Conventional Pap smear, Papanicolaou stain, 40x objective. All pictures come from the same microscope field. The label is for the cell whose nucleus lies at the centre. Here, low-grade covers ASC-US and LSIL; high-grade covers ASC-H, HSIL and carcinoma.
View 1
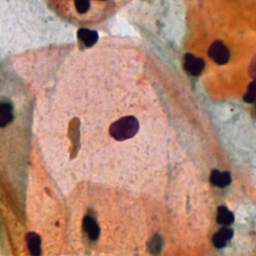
Interpretation: negative for intraepithelial lesion or malignancy (NILM).
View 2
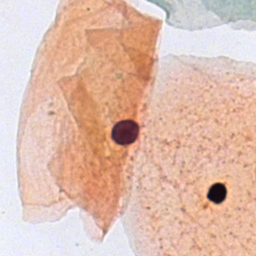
Interpretation: negative for intraepithelial lesion or malignancy (NILM).
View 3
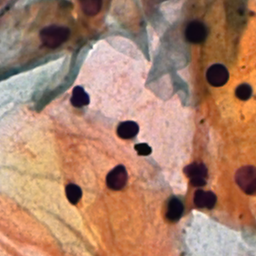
Interpretation: negative for intraepithelial lesion or malignancy (NILM).
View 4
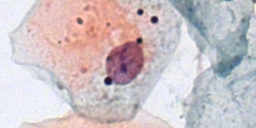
Interpretation: negative for intraepithelial lesion or malignancy (NILM).
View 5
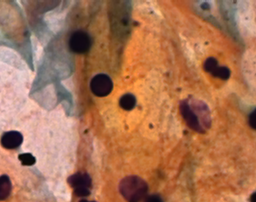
Interpretation: negative for intraepithelial lesion or malignancy (NILM).